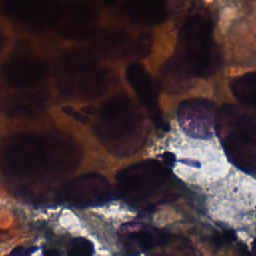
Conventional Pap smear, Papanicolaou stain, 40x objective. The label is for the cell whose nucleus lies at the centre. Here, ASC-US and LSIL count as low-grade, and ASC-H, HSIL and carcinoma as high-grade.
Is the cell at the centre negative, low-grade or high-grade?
Classified as high-grade.